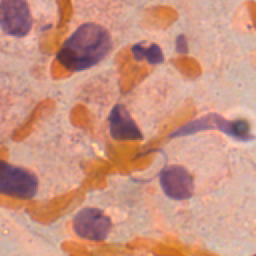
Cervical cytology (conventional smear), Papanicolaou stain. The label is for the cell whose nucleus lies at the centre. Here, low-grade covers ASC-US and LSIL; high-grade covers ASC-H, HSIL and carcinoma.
{"grade": "NILM"}